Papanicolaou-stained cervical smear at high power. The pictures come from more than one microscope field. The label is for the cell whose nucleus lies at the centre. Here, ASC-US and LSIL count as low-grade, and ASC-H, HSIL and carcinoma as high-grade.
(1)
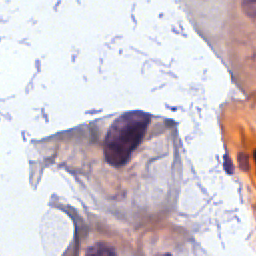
Read as low-grade range, ASC-US to LSIL.
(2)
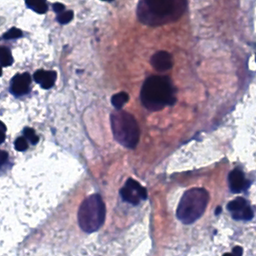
Interpretation: NILM.